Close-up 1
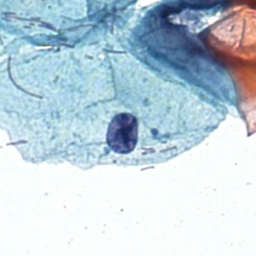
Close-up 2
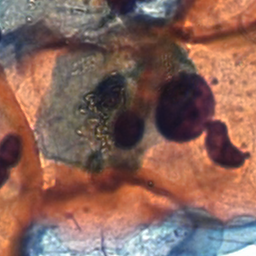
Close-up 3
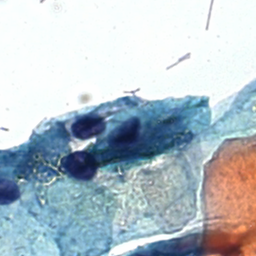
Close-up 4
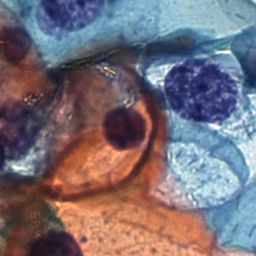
Pap test, conventional preparation, light microscopy.
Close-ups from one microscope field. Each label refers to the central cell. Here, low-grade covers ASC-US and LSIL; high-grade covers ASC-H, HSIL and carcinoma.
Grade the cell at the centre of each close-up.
Close-up 1: negative (NILM)
Close-up 2: negative (NILM)
Close-up 3: negative (NILM)
Close-up 4: low-grade range, ASC-US to LSIL